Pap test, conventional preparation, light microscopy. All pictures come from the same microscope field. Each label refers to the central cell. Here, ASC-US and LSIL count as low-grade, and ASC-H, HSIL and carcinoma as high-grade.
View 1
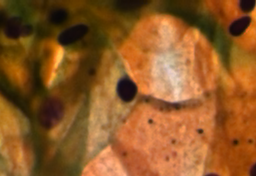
{"grade": "NILM"}
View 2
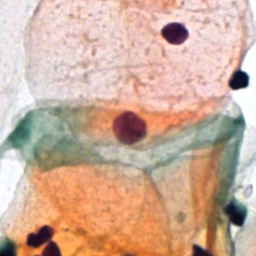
{"grade": "NILM"}
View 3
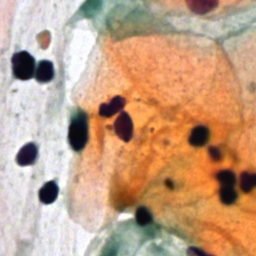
{"grade": "NILM"}
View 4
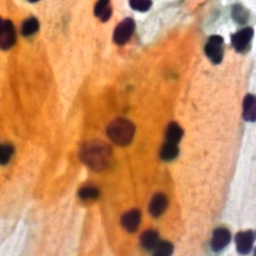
{"grade": "NILM"}
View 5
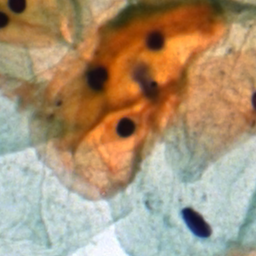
{"grade": "NILM"}